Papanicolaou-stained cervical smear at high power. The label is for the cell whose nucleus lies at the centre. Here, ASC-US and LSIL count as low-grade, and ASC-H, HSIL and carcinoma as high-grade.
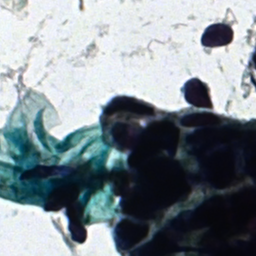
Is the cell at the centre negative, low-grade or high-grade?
Read as high-grade squamous abnormality (ASC-H, HSIL or carcinoma).